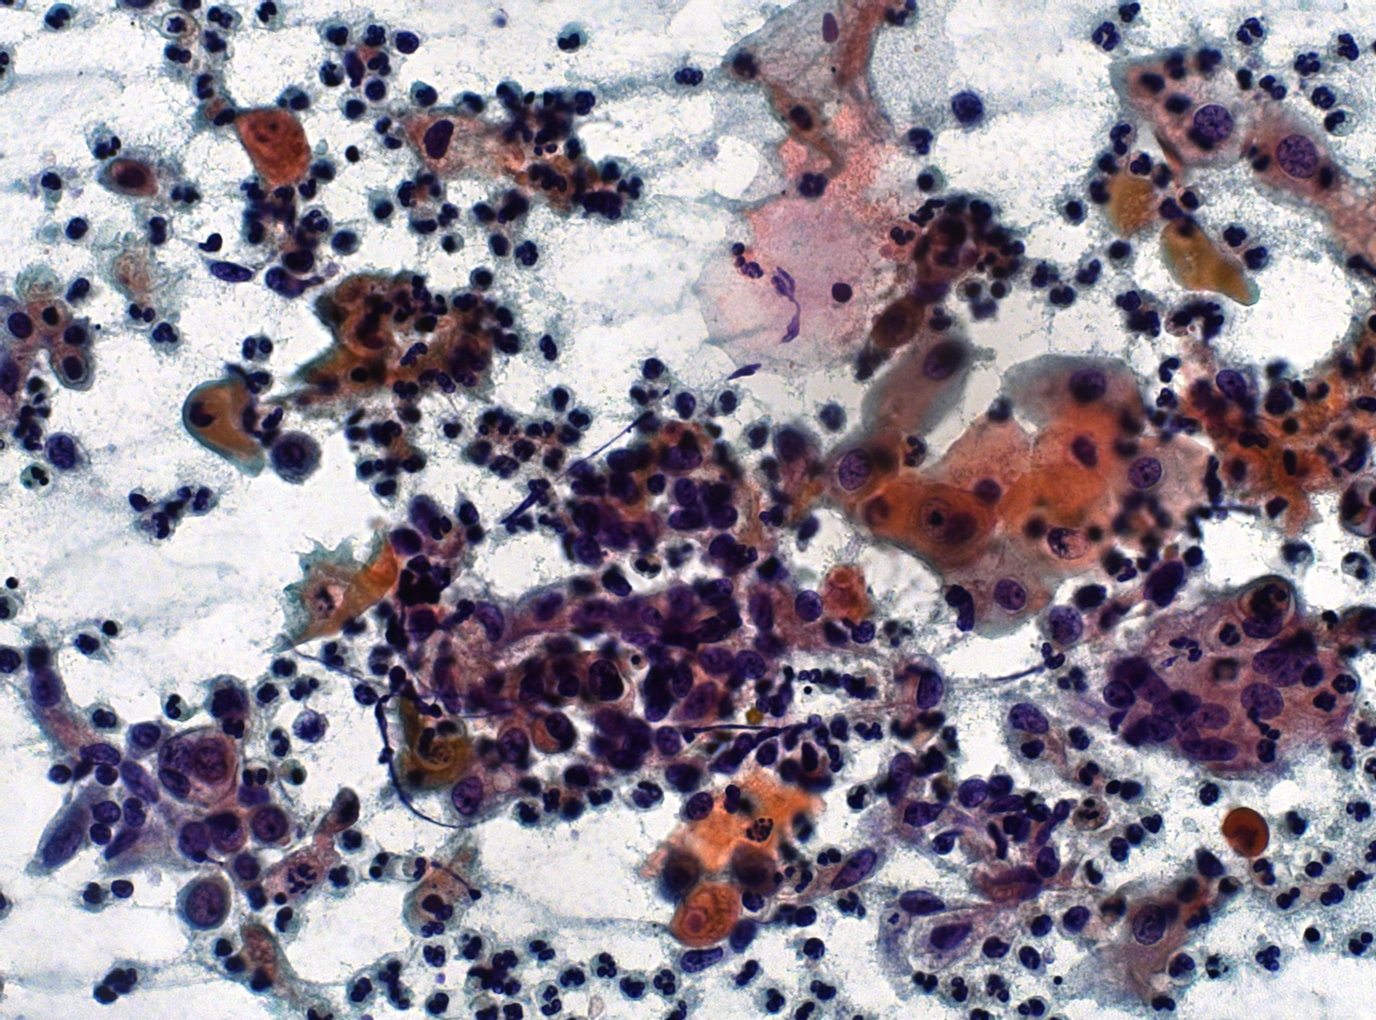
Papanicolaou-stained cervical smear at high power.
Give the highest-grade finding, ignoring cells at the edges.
High-grade (ASC-H or worse).
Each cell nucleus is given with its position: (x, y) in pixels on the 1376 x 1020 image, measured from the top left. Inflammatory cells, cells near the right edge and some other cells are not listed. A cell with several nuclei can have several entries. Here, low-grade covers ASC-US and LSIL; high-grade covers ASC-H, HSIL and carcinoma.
- (832, 28): NILM
- (269, 120): NILM
- (1216, 120): low-grade
- (439, 137): low-grade
- (133, 179): high-grade
- (232, 273): high-grade
- (843, 291): NILM
- (51, 313): high-grade
- (894, 320): high-grade
- (22, 324): high-grade
- (77, 333): high-grade
- (942, 356): low-grade
- (77, 367): high-grade
- (363, 375): low-grade
- (10, 377): high-grade
- (1085, 380): low-grade
- (1235, 384): high-grade
- (198, 419): low-grade
- (288, 452): high-grade
- (685, 456): high-grade
- (857, 470): low-grade
- (1148, 470): low-grade
- (684, 491): high-grade
- (720, 515): high-grade
- (690, 522): high-grade
- (959, 525): high-grade
- (1074, 542): low-grade
- (589, 548): high-grade
- (722, 591): high-grade
- (1012, 591): low-grade
- (682, 599): high-grade
- (593, 610): high-grade
- (765, 611): high-grade
- (491, 616): high-grade
- (425, 623): high-grade
- (1070, 626): high-grade
- (720, 661): high-grade
- (747, 662): high-grade
- (680, 676): high-grade
- (599, 679): high-grade
- (1153, 687): high-grade
- (533, 691): high-grade
- (924, 691): high-grade
- (704, 692): high-grade
- (1125, 692): high-grade
- (1179, 707): high-grade
- (1199, 713): high-grade
- (1033, 715): low-grade
- (1160, 725): high-grade
- (559, 727): high-grade
- (667, 740): high-grade
- (515, 745): high-grade
- (1215, 748): high-grade
- (100, 752): high-grade
- (620, 759): high-grade
- (202, 763): high-grade
- (678, 774): high-grade
- (900, 774): high-grade
- (468, 795): high-grade
- (1010, 801): high-grade
- (700, 805): high-grade
- (928, 811): high-grade
- (270, 820): high-grade
- (227, 835): high-grade
- (60, 841): high-grade
- (193, 841): high-grade
- (947, 841): high-grade
- (119, 846): high-grade
- (853, 866): high-grade
- (754, 872): high-grade
- (681, 880): high-grade
- (437, 901): low-grade
- (922, 901): high-grade
- (203, 909): high-grade
- (1151, 920): low-grade
- (948, 935): high-grade
- (705, 961): high-grade